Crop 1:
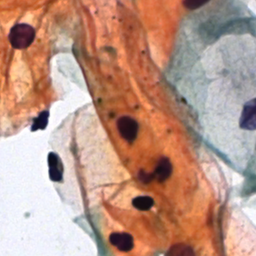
Cervical cytology (conventional smear), Papanicolaou stain.
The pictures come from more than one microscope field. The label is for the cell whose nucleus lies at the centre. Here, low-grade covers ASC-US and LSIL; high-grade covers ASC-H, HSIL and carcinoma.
Grade: negative (NILM)
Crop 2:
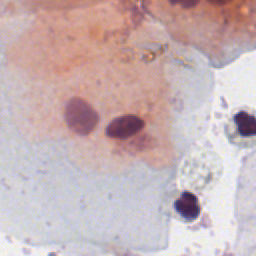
Grade: negative (NILM)
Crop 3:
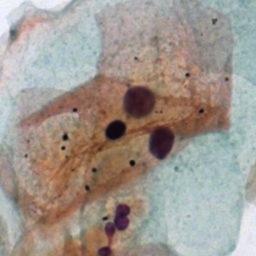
Grade: negative (NILM)
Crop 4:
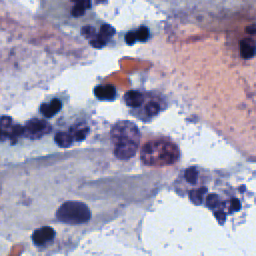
Grade: negative (NILM)
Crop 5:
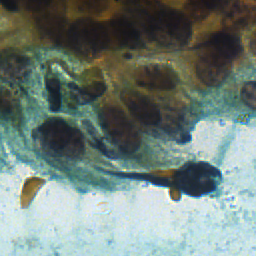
Grade: high-grade
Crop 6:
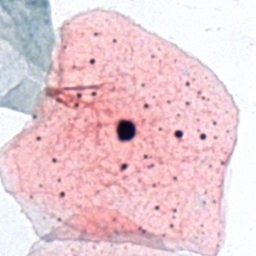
Grade: negative (NILM)
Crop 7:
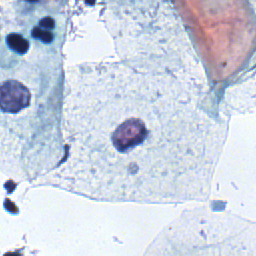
Grade: negative (NILM)
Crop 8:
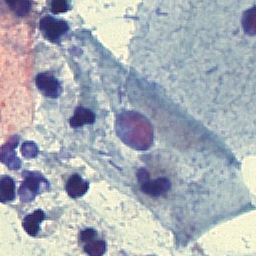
Grade: negative (NILM)